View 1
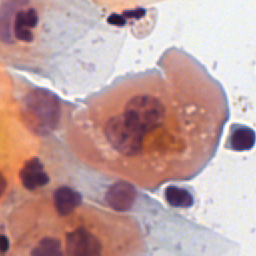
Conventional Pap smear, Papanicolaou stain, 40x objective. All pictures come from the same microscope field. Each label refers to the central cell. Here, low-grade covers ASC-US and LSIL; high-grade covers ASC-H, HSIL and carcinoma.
Seen here: atypical or low-grade squamous change (ASC-US or LSIL).
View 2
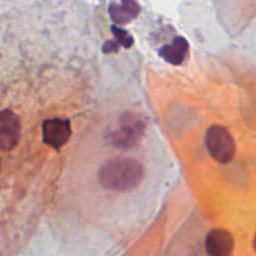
Classified as negative for intraepithelial lesion or malignancy (NILM).
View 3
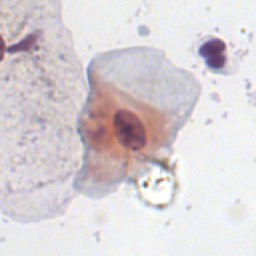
Interpretation: negative for intraepithelial lesion or malignancy (NILM).
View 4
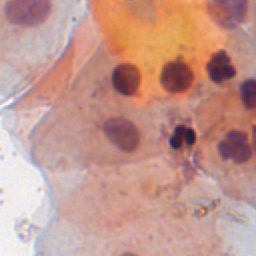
Negative for intraepithelial lesion or malignancy (NILM).
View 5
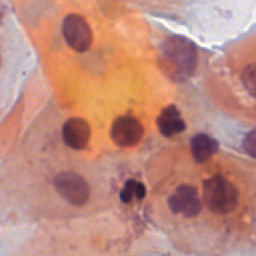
Read as negative for intraepithelial lesion or malignancy (NILM).
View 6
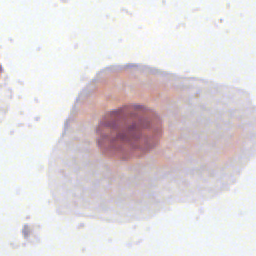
Interpretation: atypical or low-grade squamous change (ASC-US or LSIL).